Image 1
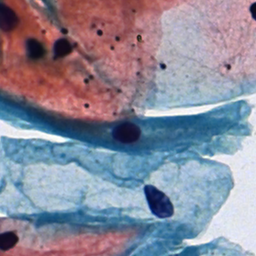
Conventional Pap smear, Papanicolaou stain, 40x objective.
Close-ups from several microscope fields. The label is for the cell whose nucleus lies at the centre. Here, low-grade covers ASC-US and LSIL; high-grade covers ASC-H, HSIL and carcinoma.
Classified as NILM.
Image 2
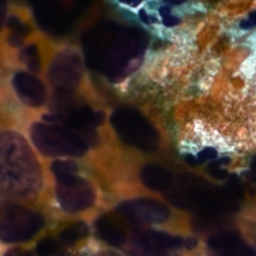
Seen here: high-grade.
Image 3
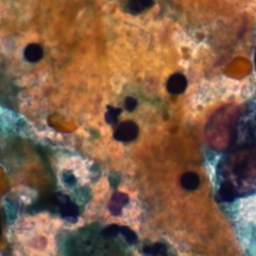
Classified as NILM.
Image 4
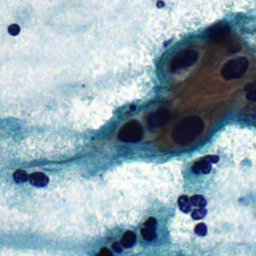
Atypical or low-grade squamous change (ASC-US or LSIL).
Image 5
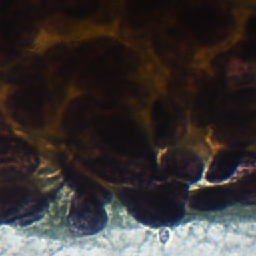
High-grade.
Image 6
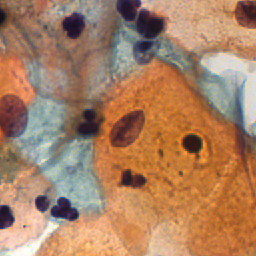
NILM.
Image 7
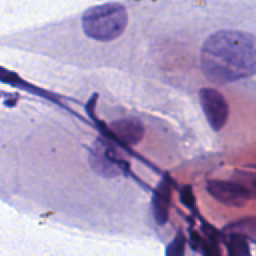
Classified as NILM.
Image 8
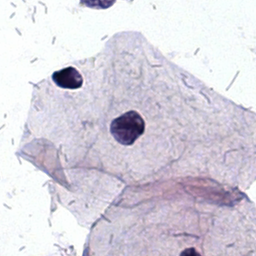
Interpretation: NILM.